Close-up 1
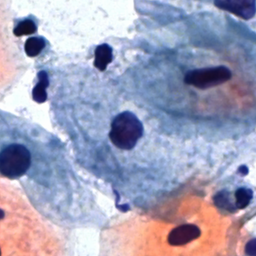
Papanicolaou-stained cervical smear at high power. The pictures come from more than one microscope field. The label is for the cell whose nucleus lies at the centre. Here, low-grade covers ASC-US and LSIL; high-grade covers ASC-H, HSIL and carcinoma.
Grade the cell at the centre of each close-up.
Seen here: NILM.
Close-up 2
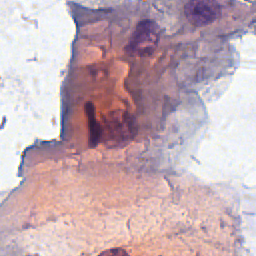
Read as NILM.
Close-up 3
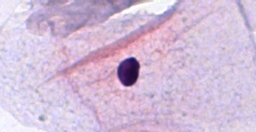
Read as NILM.